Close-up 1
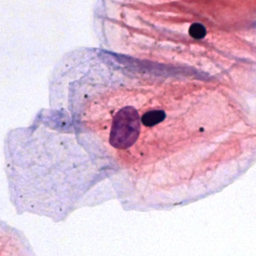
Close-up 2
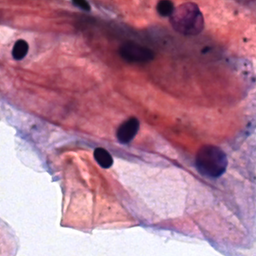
Papanicolaou-stained cervical smear at high power.
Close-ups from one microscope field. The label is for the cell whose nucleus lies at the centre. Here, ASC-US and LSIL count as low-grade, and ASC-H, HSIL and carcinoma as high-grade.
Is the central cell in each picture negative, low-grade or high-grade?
Close-up 1: NILM
Close-up 2: NILM